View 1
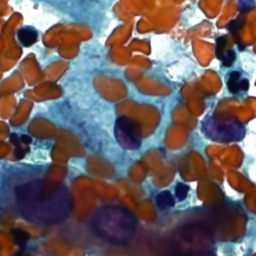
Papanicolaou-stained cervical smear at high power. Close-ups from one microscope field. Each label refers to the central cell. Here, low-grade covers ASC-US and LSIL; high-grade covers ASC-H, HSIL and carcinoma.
Grade: negative for intraepithelial lesion or malignancy (NILM)
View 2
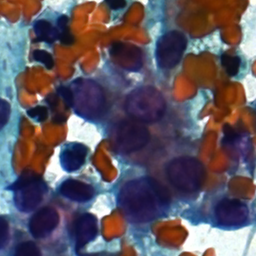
Grade: high-grade squamous abnormality (ASC-H, HSIL or carcinoma)
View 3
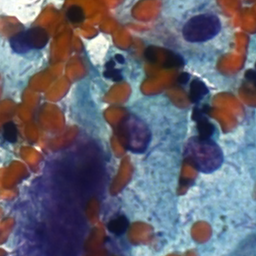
Grade: negative for intraepithelial lesion or malignancy (NILM)